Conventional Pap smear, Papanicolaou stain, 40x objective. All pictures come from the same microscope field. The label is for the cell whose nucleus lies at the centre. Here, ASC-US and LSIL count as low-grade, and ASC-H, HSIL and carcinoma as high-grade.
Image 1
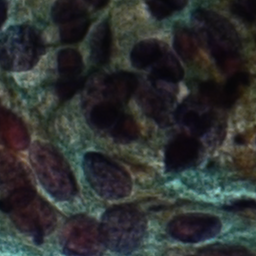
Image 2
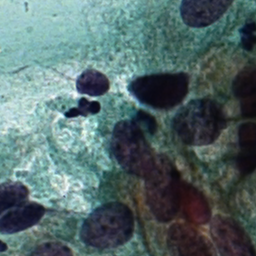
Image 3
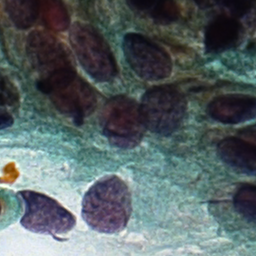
Image 1: high-grade (ASC-H or worse)
Image 2: high-grade (ASC-H or worse)
Image 3: high-grade (ASC-H or worse)